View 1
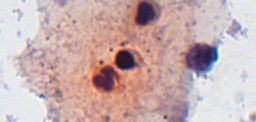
Pap test, conventional preparation, light microscopy.
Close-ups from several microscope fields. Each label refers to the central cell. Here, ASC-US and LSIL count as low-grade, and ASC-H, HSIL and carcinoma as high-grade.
Negative (NILM).
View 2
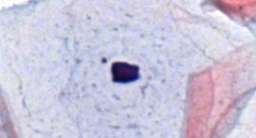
Interpretation: negative (NILM).
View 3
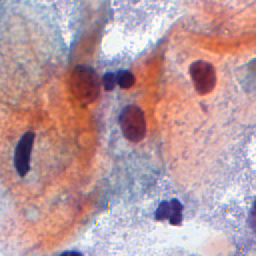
Interpretation: negative (NILM).
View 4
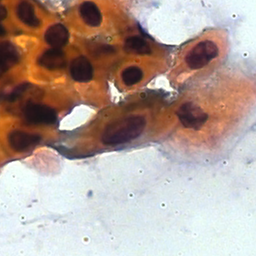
Interpretation: low-grade range, ASC-US to LSIL.
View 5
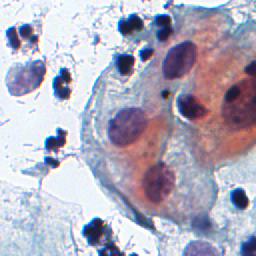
Interpretation: negative (NILM).
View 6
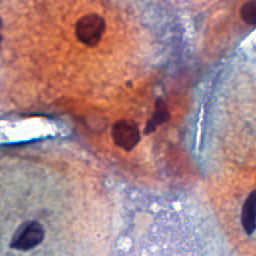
Interpretation: negative (NILM).
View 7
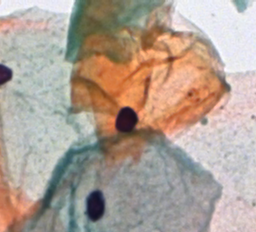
Read as negative (NILM).
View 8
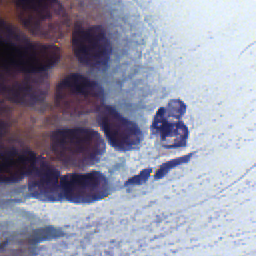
Seen here: high-grade (ASC-H or worse).